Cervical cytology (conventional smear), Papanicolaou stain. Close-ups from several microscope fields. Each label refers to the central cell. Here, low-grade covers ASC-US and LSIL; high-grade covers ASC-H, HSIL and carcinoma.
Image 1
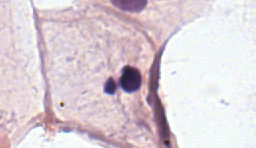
Negative (NILM).
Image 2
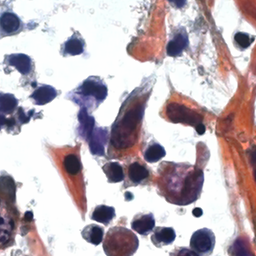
Seen here: high-grade (ASC-H or worse).
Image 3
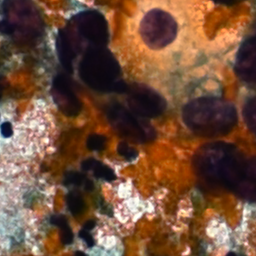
Read as high-grade (ASC-H or worse).
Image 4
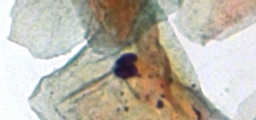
Seen here: negative (NILM).
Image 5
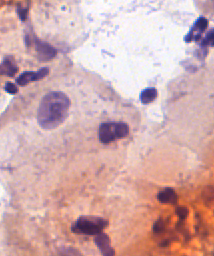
Interpretation: negative (NILM).
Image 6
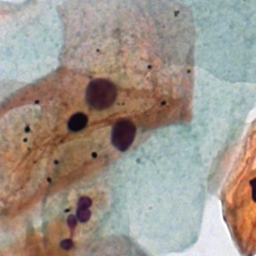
Negative (NILM).
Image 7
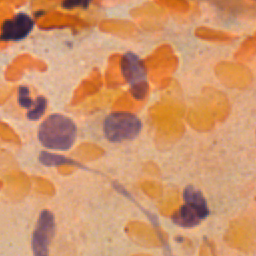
Interpretation: negative (NILM).
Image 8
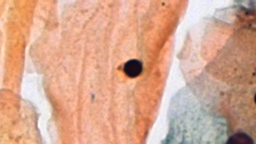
Classified as negative (NILM).